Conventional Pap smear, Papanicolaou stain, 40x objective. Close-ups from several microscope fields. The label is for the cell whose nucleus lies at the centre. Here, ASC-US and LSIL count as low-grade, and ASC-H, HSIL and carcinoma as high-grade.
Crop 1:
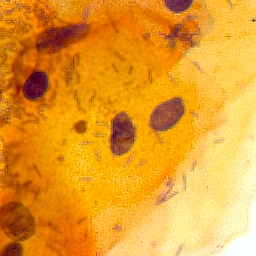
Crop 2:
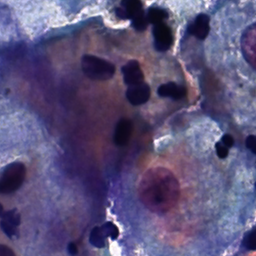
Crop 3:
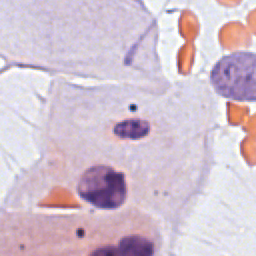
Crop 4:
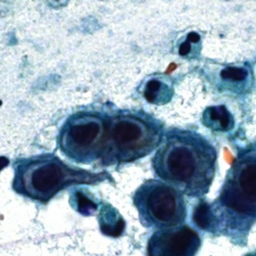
Crop 1: negative for intraepithelial lesion or malignancy (NILM)
Crop 2: negative for intraepithelial lesion or malignancy (NILM)
Crop 3: negative for intraepithelial lesion or malignancy (NILM)
Crop 4: high-grade range, ASC-H to squamous cell carcinoma